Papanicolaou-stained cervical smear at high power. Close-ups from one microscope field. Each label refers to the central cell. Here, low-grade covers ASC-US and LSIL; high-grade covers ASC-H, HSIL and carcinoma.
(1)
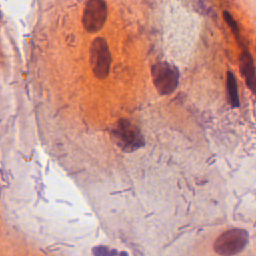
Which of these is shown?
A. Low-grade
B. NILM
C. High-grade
B. NILM
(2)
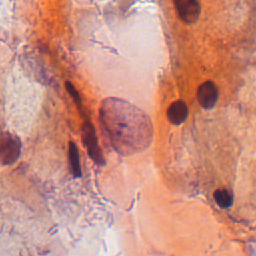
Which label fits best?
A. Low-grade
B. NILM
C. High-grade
A. Low-grade
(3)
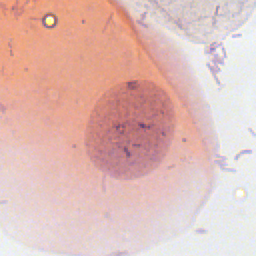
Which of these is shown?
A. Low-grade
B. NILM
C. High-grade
A. Low-grade